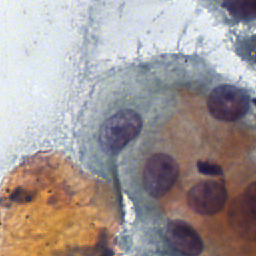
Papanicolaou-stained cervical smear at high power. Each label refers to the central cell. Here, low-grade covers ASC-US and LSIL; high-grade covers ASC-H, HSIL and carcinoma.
Grade: atypical or low-grade squamous change (ASC-US or LSIL)